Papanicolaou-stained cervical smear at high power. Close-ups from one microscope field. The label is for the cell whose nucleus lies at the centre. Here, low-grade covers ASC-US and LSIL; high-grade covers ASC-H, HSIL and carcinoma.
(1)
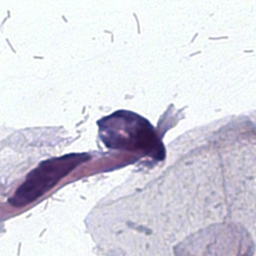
Seen here: low-grade.
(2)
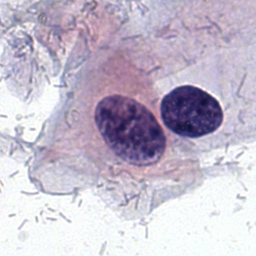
Seen here: low-grade.